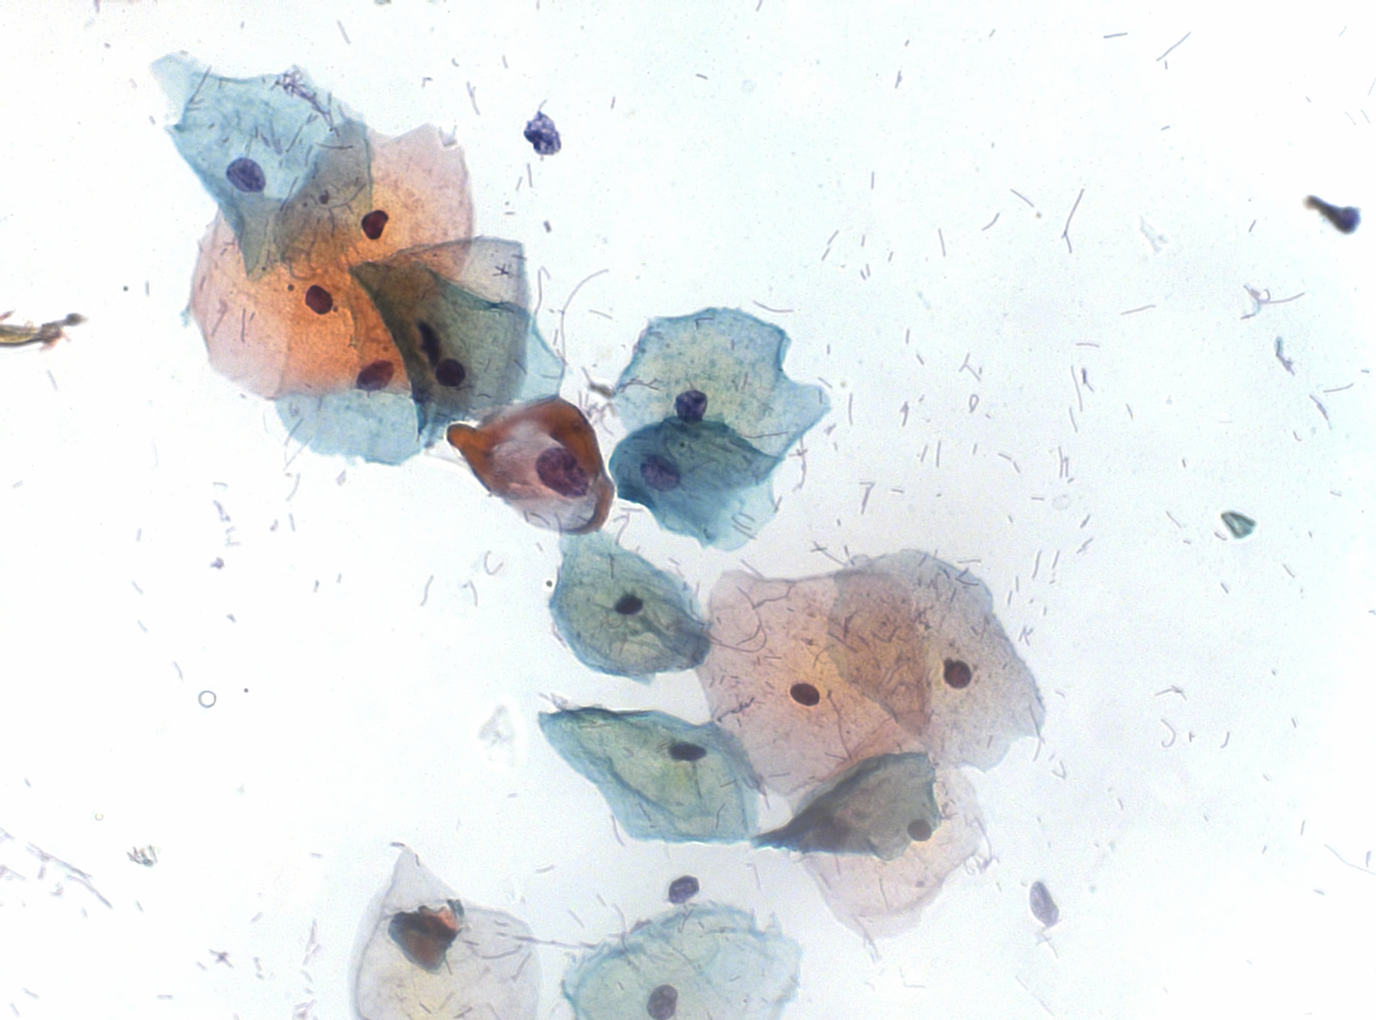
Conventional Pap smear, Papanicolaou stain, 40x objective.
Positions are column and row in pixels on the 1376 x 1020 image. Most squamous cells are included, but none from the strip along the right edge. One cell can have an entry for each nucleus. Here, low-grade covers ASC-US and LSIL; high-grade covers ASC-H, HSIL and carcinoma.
Atypical or low-grade squamous change (ASC-US or LSIL): column 565, row 471; column 425, row 937
NILM: column 244, row 173; column 375, row 221; column 318, row 300; column 431, row 342; column 452, row 370; column 375, row 375; column 694, row 406; column 663, row 475; column 630, row 607; column 956, row 670; column 804, row 691; column 686, row 748; column 921, row 831; column 660, row 1004
Highest grade among these cells: low-grade (ASC-US or LSIL).